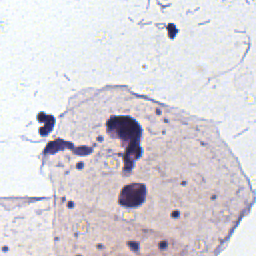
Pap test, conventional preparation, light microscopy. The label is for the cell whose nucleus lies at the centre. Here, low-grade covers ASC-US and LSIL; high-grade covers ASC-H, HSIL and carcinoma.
Seen here: negative (NILM).